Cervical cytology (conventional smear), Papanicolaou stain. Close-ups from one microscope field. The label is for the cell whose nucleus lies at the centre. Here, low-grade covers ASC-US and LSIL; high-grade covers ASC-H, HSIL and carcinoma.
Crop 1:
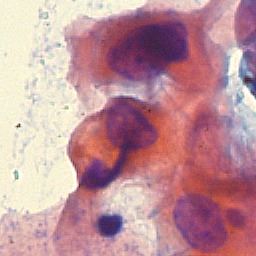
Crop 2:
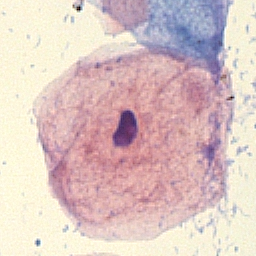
Crop 1: low-grade
Crop 2: negative for intraepithelial lesion or malignancy (NILM)